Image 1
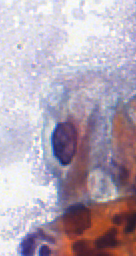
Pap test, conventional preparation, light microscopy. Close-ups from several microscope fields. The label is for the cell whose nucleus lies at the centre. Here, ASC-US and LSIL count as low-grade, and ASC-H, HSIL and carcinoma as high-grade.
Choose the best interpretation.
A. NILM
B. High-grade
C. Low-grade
A. NILM
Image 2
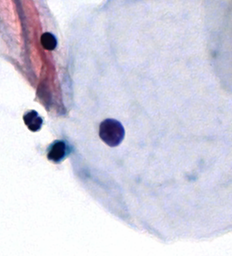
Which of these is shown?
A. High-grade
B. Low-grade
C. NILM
C. NILM
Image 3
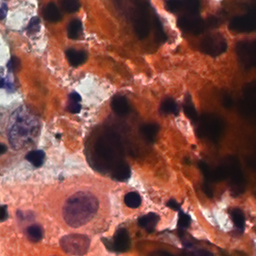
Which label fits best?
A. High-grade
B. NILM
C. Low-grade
C. Low-grade